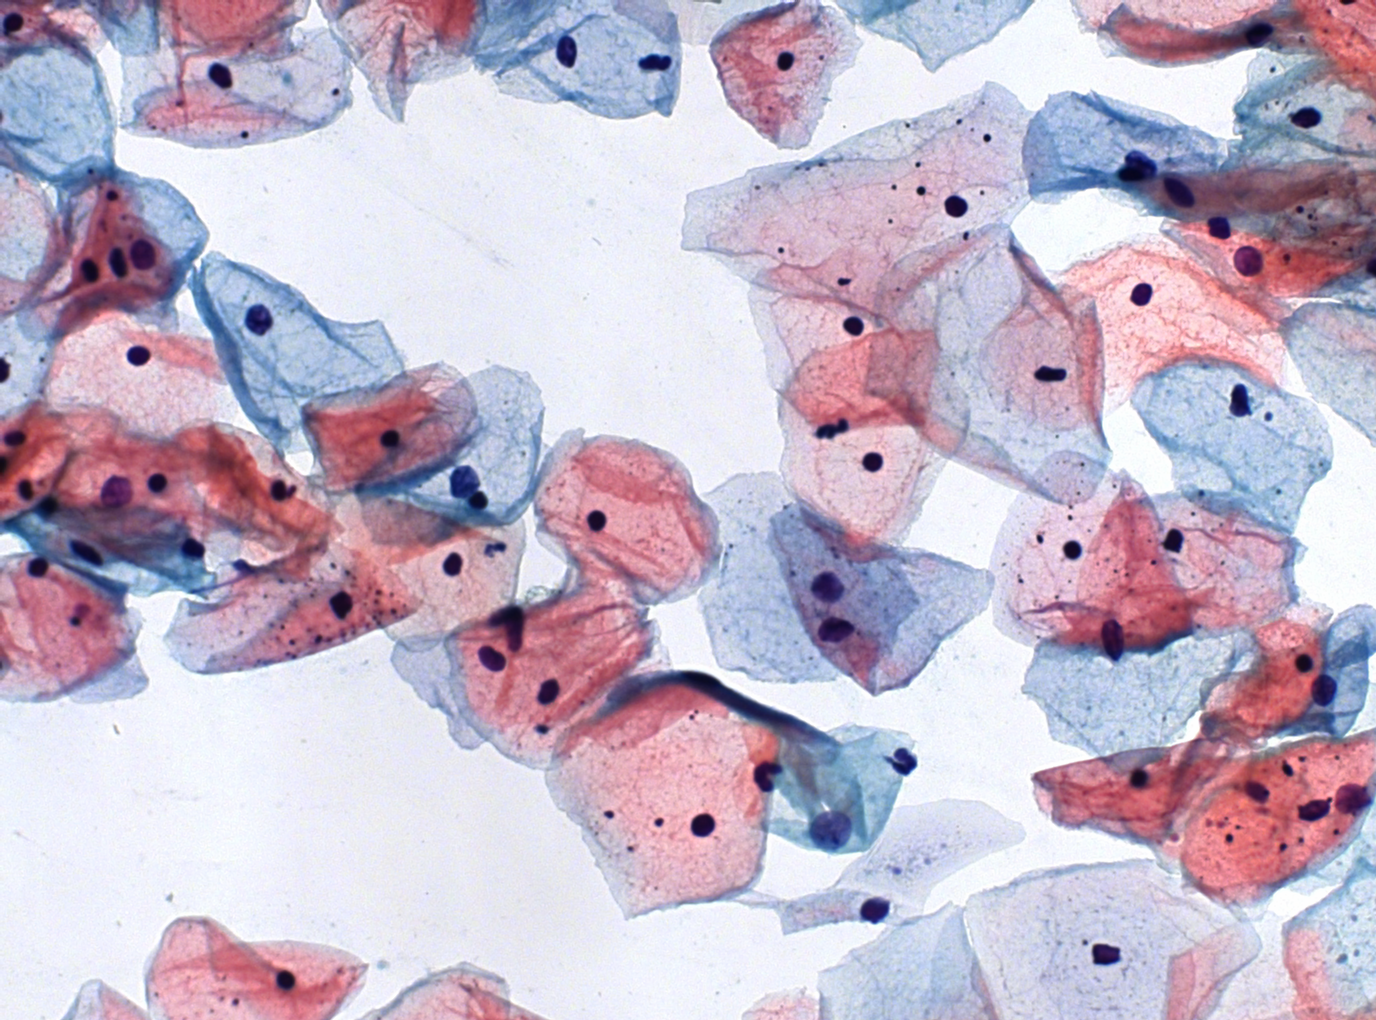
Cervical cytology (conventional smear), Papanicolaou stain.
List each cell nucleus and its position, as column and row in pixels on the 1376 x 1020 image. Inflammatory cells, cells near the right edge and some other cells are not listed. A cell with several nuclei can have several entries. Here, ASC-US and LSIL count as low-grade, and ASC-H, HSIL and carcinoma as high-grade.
1. NILM: column 14, row 20
2. NILM: column 1258, row 30
3. NILM: column 569, row 50
4. NILM: column 786, row 63
5. NILM: column 220, row 71
6. NILM: column 1142, row 159
7. NILM: column 1182, row 191
8. NILM: column 957, row 206
9. NILM: column 1220, row 227
10. NILM: column 145, row 252
11. NILM: column 1250, row 257
12. NILM: column 119, row 263
13. NILM: column 1141, row 293
14. NILM: column 258, row 318
15. NILM: column 852, row 323
16. NILM: column 141, row 351
17. NILM: column 1052, row 369
18. NILM: column 1241, row 404
19. NILM: column 391, row 437
20. NILM: column 877, row 461
21. NILM: column 467, row 477
22. NILM: column 156, row 481
23. NILM: column 117, row 492
24. NILM: column 478, row 499
25. NILM: column 596, row 517
26. NILM: column 1075, row 545
27. NILM: column 1175, row 545
28. NILM: column 196, row 550
29. NILM: column 92, row 551
30. NILM: column 42, row 563
31. NILM: column 453, row 563
32. NILM: column 825, row 582
33. NILM: column 344, row 597
34. NILM: column 835, row 630
35. NILM: column 1116, row 641
36. NILM: column 486, row 654
37. NILM: column 548, row 693
38. NILM: column 1142, row 779
39. NILM: column 1262, row 791
40. NILM: column 705, row 823
41. NILM: column 833, row 830
42. NILM: column 876, row 906
43. NILM: column 1109, row 951
44. NILM: column 287, row 974
Highest grade among these cells: negative for intraepithelial lesion or malignancy (NILM).